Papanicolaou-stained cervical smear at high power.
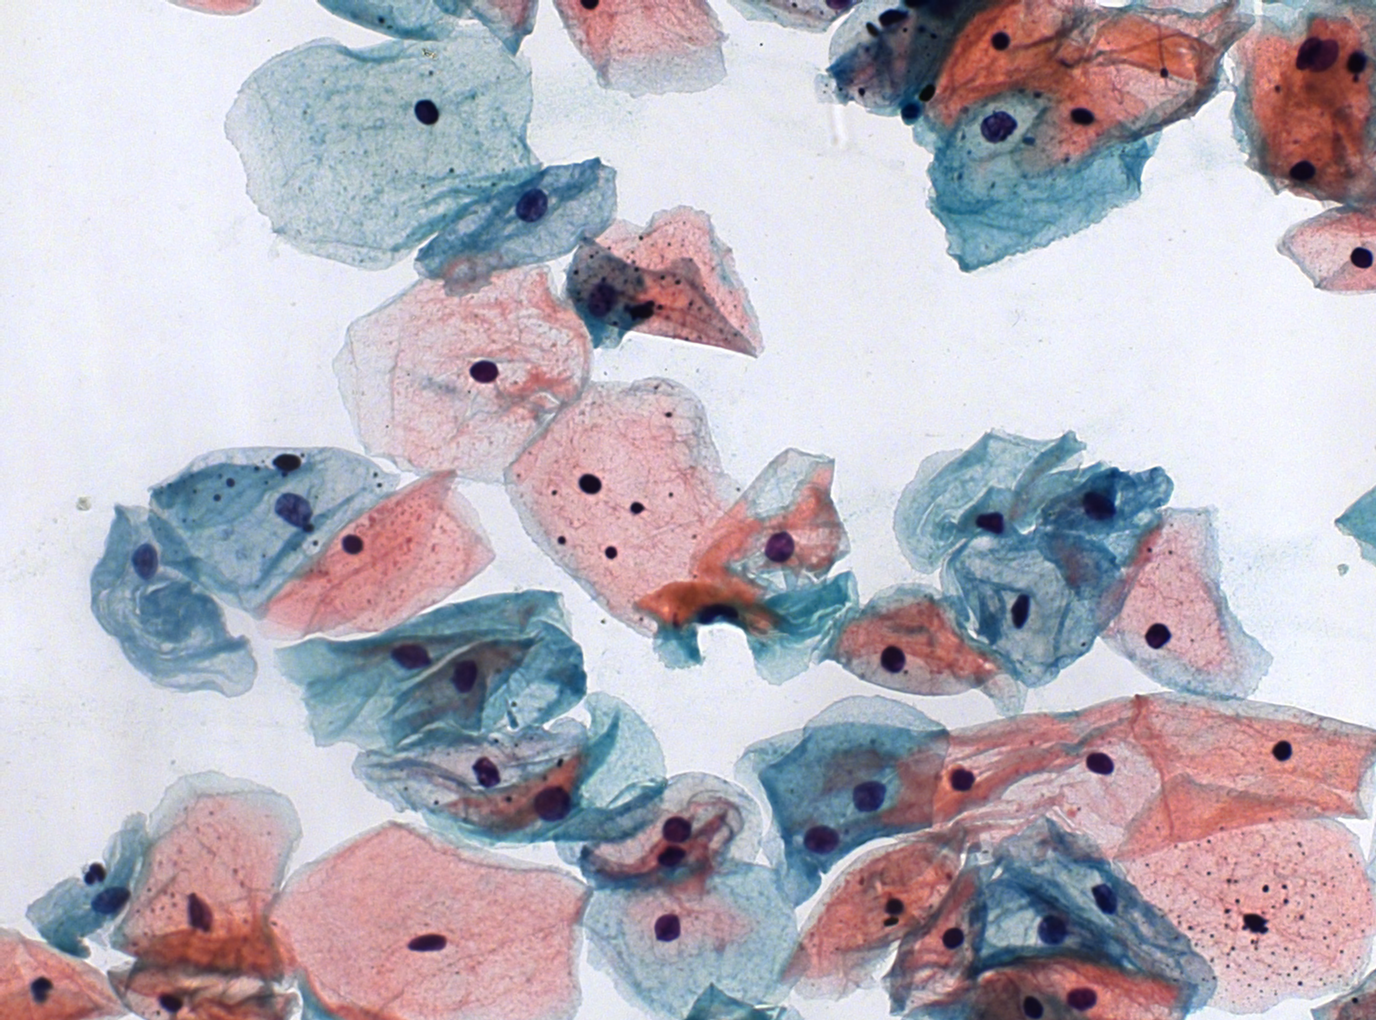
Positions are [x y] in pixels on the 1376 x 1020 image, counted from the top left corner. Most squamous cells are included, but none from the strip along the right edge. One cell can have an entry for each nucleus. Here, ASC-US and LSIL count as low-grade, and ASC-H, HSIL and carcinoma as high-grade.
NILM at [892 13]
NILM at [1000 36]
NILM at [428 113]
NILM at [1084 117]
NILM at [1005 122]
NILM at [530 202]
NILM at [602 294]
NILM at [497 370]
NILM at [288 470]
NILM at [602 486]
NILM at [1097 504]
NILM at [293 510]
NILM at [995 524]
NILM at [354 537]
NILM at [768 546]
NILM at [149 555]
NILM at [1028 612]
NILM at [1162 640]
NILM at [890 652]
NILM at [407 656]
NILM at [474 674]
NILM at [1102 755]
NILM at [497 769]
NILM at [867 786]
NILM at [963 787]
NILM at [559 807]
NILM at [672 826]
NILM at [825 832]
NILM at [682 849]
NILM at [114 896]
NILM at [1109 897]
NILM at [893 910]
NILM at [194 917]
NILM at [675 927]
NILM at [964 935]
NILM at [1057 935]
NILM at [429 941]
NILM at [39 984]
NILM at [173 1000]
Highest grade among these cells: negative for intraepithelial lesion or malignancy (NILM).